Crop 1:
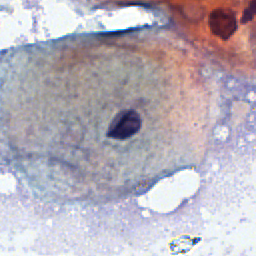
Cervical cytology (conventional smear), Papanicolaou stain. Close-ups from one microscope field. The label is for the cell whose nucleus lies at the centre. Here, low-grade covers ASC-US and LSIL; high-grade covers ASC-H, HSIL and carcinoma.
Grade: negative for intraepithelial lesion or malignancy (NILM)
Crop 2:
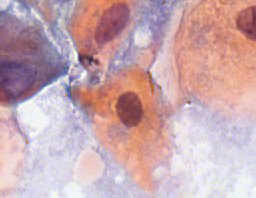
Grade: negative for intraepithelial lesion or malignancy (NILM)